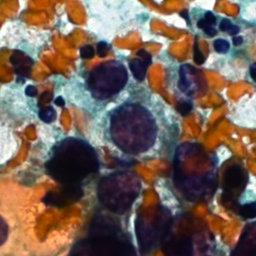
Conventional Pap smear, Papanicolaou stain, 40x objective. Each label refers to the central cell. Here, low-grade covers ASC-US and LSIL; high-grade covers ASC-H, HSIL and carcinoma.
Grade: high-grade range, ASC-H to squamous cell carcinoma